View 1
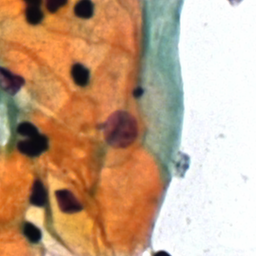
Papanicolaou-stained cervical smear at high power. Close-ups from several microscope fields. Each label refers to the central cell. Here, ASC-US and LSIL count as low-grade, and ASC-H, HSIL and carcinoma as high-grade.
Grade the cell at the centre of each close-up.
Read as negative for intraepithelial lesion or malignancy (NILM).
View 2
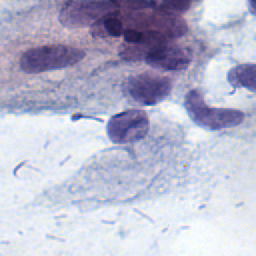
Classified as negative for intraepithelial lesion or malignancy (NILM).
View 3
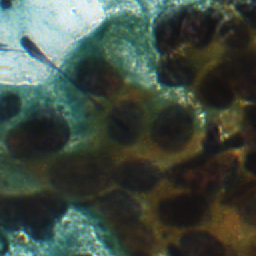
Seen here: high-grade range, ASC-H to squamous cell carcinoma.
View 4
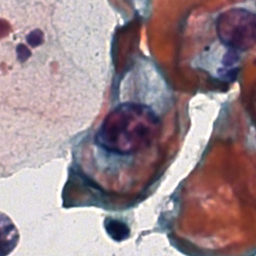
Interpretation: low-grade.
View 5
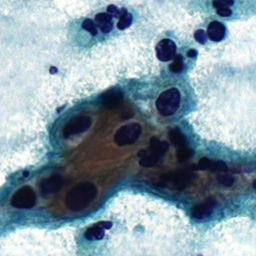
Classified as low-grade.
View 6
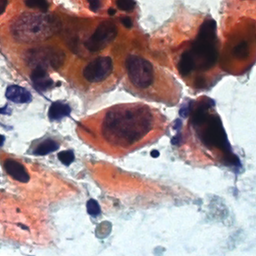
Interpretation: high-grade range, ASC-H to squamous cell carcinoma.